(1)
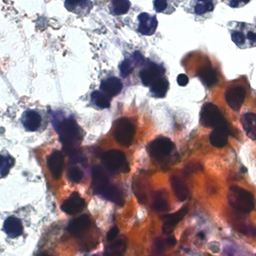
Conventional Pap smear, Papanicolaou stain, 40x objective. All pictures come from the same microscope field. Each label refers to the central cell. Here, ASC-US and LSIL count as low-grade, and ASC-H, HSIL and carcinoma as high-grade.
Interpretation: high-grade (ASC-H or worse).
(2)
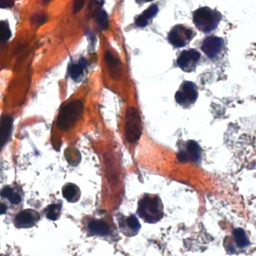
Interpretation: high-grade (ASC-H or worse).